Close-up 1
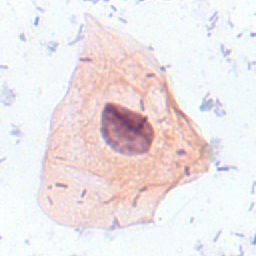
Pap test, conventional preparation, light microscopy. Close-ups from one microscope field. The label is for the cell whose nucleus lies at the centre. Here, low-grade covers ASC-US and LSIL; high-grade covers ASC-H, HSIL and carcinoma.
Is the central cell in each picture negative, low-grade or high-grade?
Read as low-grade range, ASC-US to LSIL.
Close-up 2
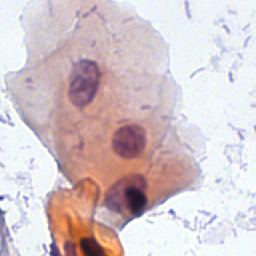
Interpretation: negative for intraepithelial lesion or malignancy (NILM).
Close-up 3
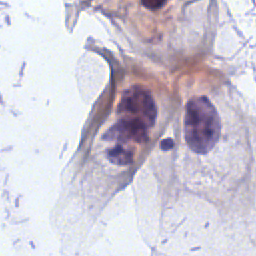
Read as low-grade range, ASC-US to LSIL.
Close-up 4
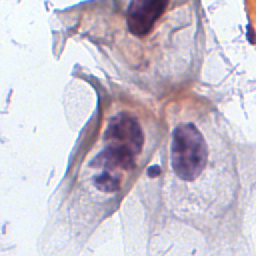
Read as low-grade range, ASC-US to LSIL.
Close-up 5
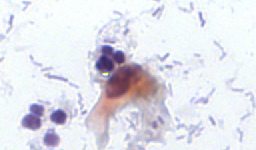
Interpretation: negative for intraepithelial lesion or malignancy (NILM).